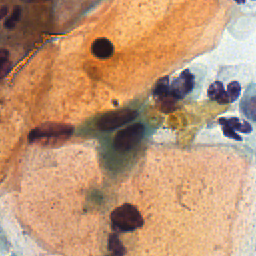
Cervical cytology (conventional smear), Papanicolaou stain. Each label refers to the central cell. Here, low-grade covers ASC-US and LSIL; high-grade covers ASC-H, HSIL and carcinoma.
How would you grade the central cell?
Seen here: negative for intraepithelial lesion or malignancy (NILM).